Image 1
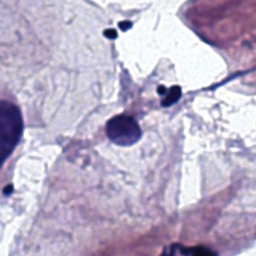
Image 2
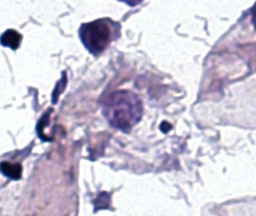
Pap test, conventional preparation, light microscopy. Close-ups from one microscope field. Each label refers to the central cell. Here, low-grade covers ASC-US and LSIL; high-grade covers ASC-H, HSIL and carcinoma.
Image 1: negative (NILM)
Image 2: negative (NILM)